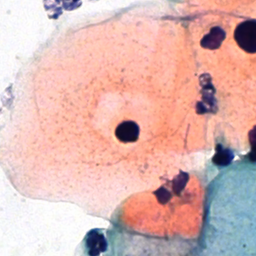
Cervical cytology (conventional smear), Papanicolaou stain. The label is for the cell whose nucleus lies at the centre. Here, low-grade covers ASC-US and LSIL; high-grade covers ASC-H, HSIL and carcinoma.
Seen here: negative (NILM).